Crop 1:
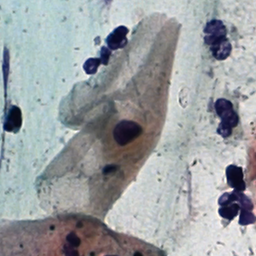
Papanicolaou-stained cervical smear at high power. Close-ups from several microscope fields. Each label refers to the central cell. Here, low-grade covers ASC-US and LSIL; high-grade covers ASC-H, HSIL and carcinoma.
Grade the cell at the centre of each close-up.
Seen here: NILM.
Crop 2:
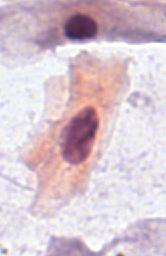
Classified as atypical or low-grade squamous change (ASC-US or LSIL).
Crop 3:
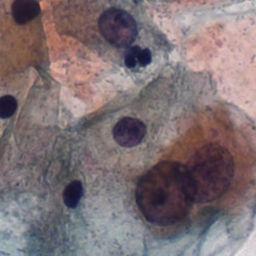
Seen here: atypical or low-grade squamous change (ASC-US or LSIL).
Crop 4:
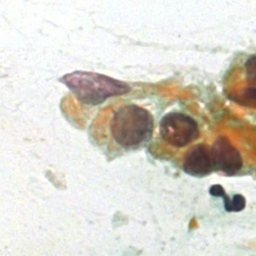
Interpretation: high-grade (ASC-H or worse).
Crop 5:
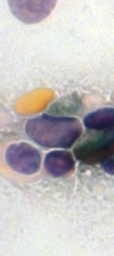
Seen here: high-grade (ASC-H or worse).
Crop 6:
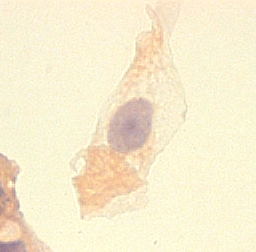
Classified as atypical or low-grade squamous change (ASC-US or LSIL).